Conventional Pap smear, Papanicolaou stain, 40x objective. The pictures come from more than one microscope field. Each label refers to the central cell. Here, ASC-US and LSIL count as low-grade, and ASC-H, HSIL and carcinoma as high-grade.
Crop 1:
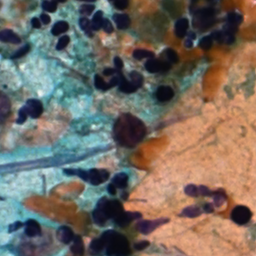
Grade: negative for intraepithelial lesion or malignancy (NILM)
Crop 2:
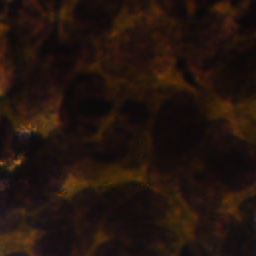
Grade: high-grade squamous abnormality (ASC-H, HSIL or carcinoma)
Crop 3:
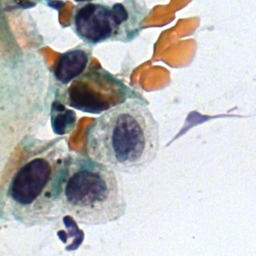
Grade: high-grade squamous abnormality (ASC-H, HSIL or carcinoma)
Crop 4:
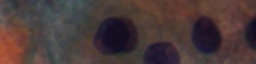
Grade: negative for intraepithelial lesion or malignancy (NILM)